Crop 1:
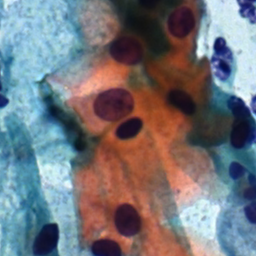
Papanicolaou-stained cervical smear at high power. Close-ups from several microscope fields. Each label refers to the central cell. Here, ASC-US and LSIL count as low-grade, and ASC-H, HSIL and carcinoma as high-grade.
Grade: NILM
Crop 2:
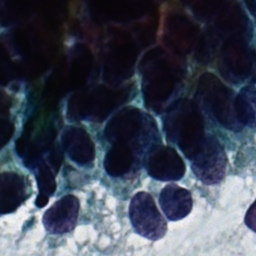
Grade: high-grade (ASC-H or worse)